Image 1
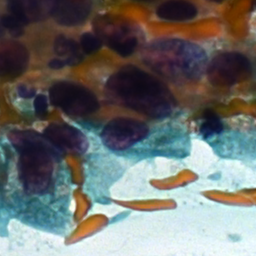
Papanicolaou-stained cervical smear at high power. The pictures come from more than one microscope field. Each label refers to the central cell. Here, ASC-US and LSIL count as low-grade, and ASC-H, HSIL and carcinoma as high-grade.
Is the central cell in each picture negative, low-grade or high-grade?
Classified as high-grade squamous abnormality (ASC-H, HSIL or carcinoma).
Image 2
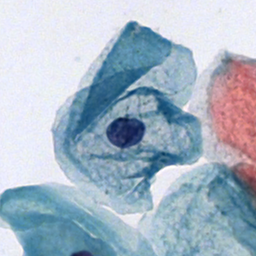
Classified as NILM.
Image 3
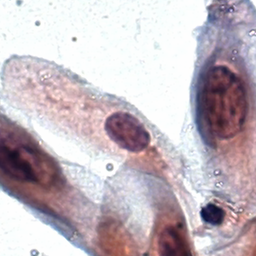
Read as atypical or low-grade squamous change (ASC-US or LSIL).